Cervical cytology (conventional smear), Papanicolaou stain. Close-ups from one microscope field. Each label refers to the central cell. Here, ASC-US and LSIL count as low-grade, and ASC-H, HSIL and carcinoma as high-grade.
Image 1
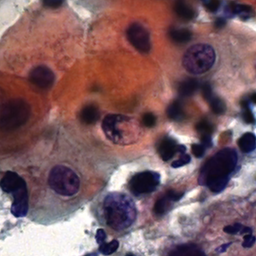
Atypical or low-grade squamous change (ASC-US or LSIL).
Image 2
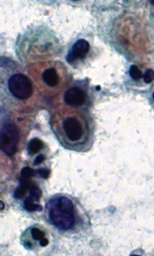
Read as high-grade squamous abnormality (ASC-H, HSIL or carcinoma).
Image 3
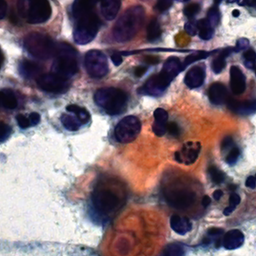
Seen here: high-grade squamous abnormality (ASC-H, HSIL or carcinoma).
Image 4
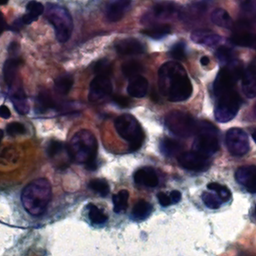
Interpretation: high-grade squamous abnormality (ASC-H, HSIL or carcinoma).
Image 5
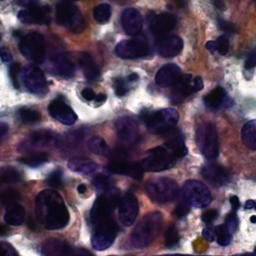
Interpretation: high-grade squamous abnormality (ASC-H, HSIL or carcinoma).